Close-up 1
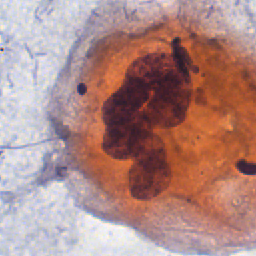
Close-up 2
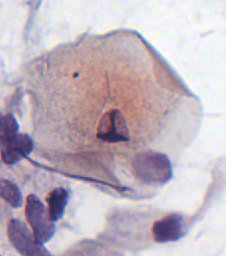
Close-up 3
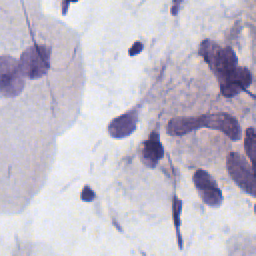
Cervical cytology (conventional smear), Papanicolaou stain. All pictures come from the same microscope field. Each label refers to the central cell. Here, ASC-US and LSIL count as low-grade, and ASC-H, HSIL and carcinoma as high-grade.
Close-up 1: low-grade range, ASC-US to LSIL
Close-up 2: NILM
Close-up 3: NILM